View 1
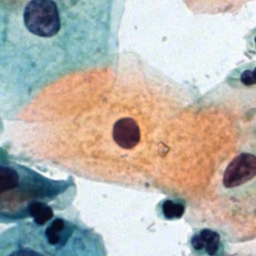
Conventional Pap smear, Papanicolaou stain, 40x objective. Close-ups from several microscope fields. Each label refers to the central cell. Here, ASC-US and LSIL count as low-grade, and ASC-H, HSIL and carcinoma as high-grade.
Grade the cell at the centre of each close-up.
Interpretation: negative for intraepithelial lesion or malignancy (NILM).
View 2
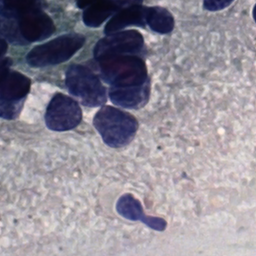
High-grade squamous abnormality (ASC-H, HSIL or carcinoma).
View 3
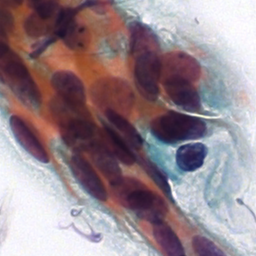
Seen here: high-grade squamous abnormality (ASC-H, HSIL or carcinoma).
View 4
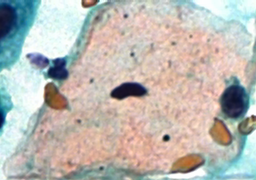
Classified as negative for intraepithelial lesion or malignancy (NILM).
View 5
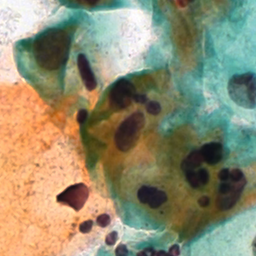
Read as negative for intraepithelial lesion or malignancy (NILM).